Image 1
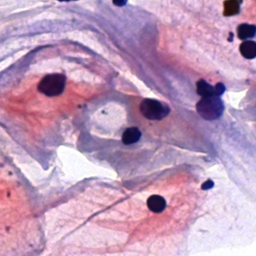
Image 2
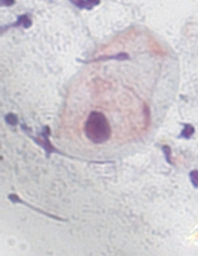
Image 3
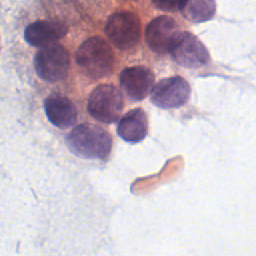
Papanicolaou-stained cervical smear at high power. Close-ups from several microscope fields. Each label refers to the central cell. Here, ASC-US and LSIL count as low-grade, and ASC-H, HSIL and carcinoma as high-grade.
Image 1: negative for intraepithelial lesion or malignancy (NILM)
Image 2: negative for intraepithelial lesion or malignancy (NILM)
Image 3: negative for intraepithelial lesion or malignancy (NILM)